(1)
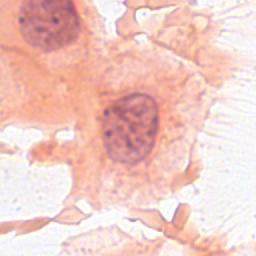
Papanicolaou-stained cervical smear at high power.
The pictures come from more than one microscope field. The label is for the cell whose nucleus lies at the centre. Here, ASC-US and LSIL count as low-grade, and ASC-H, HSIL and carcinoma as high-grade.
{"grade": "low-grade"}
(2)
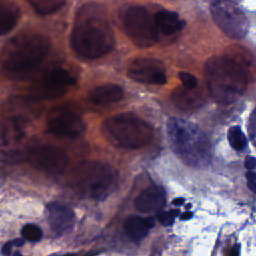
{"grade": "high-grade"}
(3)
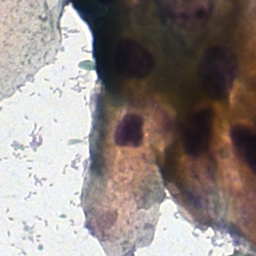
{"grade": "low-grade"}